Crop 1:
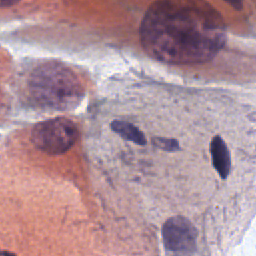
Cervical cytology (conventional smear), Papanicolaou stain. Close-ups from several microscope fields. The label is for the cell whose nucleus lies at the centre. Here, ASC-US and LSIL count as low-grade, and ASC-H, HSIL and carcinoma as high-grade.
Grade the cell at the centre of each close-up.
Seen here: negative (NILM).
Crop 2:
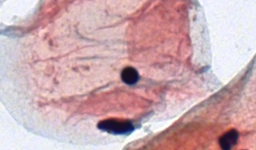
Negative (NILM).
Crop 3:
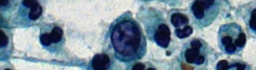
Classified as high-grade range, ASC-H to squamous cell carcinoma.
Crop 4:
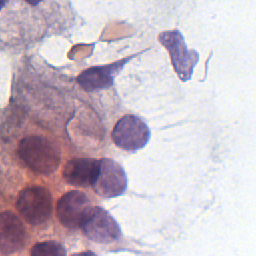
Negative (NILM).
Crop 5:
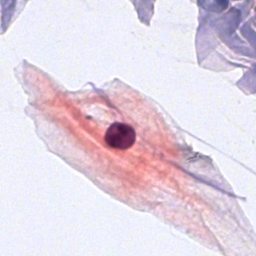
Seen here: negative (NILM).